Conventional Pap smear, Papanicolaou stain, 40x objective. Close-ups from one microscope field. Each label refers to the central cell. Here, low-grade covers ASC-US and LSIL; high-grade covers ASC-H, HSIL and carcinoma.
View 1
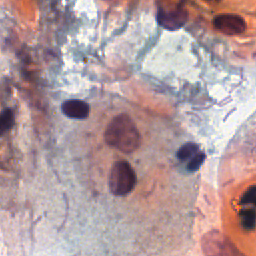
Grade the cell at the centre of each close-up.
Seen here: negative (NILM).
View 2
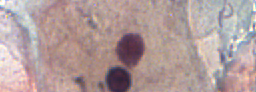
Negative (NILM).
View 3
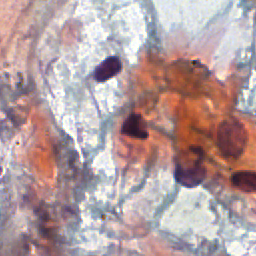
Negative (NILM).
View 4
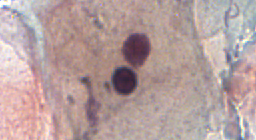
Read as negative (NILM).
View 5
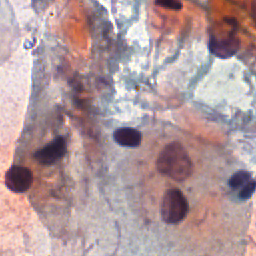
Interpretation: negative (NILM).